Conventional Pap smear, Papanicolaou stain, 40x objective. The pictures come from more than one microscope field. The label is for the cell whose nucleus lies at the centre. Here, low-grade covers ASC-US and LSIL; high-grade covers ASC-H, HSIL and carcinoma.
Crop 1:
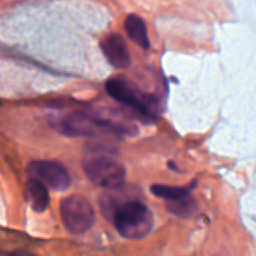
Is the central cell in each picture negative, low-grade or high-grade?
Classified as NILM.
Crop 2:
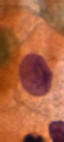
Read as NILM.
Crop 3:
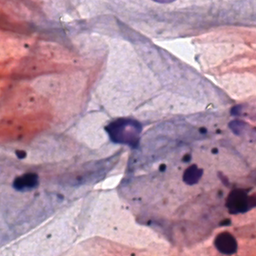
Interpretation: NILM.
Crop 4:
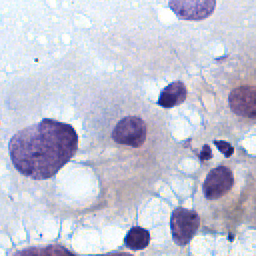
NILM.